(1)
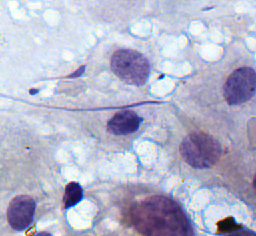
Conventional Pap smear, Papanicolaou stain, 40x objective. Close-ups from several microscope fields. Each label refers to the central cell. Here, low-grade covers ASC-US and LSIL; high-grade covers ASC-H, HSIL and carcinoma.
{"grade": "NILM"}
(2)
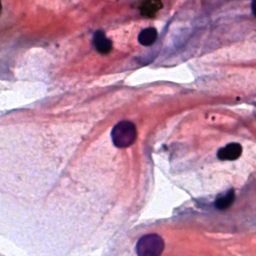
{"grade": "NILM"}
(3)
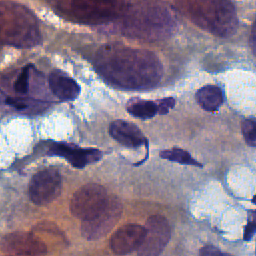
{"grade": "NILM"}
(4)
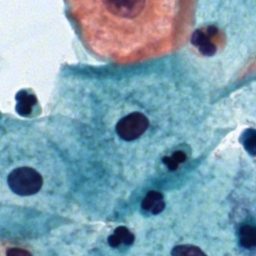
{"grade": "NILM"}
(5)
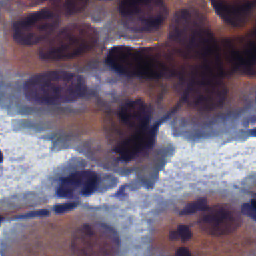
{"grade": "high-grade"}
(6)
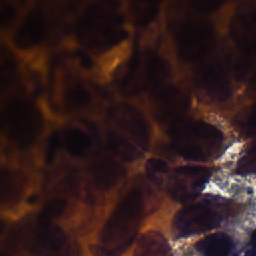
{"grade": "high-grade"}